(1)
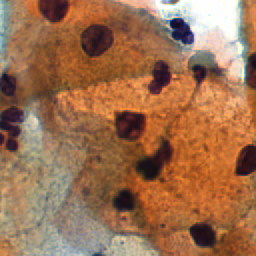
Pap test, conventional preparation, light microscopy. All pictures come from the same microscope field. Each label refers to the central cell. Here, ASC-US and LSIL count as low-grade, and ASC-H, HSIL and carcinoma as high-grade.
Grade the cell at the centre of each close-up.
Seen here: negative for intraepithelial lesion or malignancy (NILM).
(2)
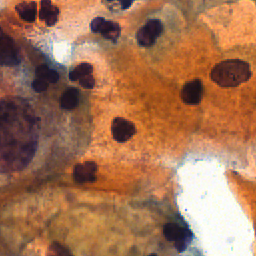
Classified as negative for intraepithelial lesion or malignancy (NILM).
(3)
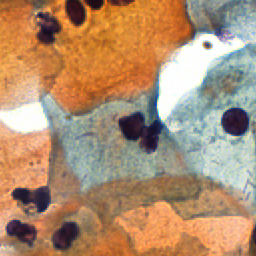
Read as negative for intraepithelial lesion or malignancy (NILM).
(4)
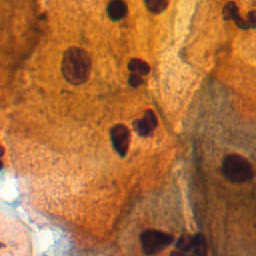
Negative for intraepithelial lesion or malignancy (NILM).